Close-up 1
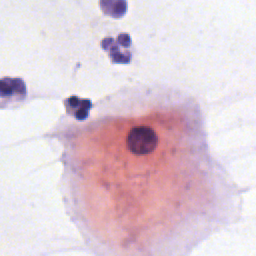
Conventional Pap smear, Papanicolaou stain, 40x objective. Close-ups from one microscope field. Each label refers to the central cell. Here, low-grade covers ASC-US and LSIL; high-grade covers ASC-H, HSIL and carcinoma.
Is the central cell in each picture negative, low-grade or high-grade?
Seen here: negative (NILM).
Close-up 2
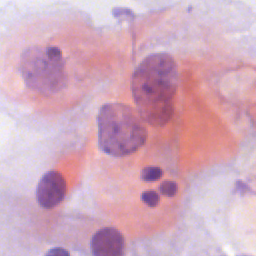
Classified as atypical or low-grade squamous change (ASC-US or LSIL).
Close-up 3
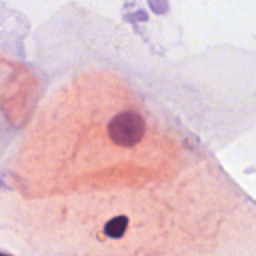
Seen here: negative (NILM).
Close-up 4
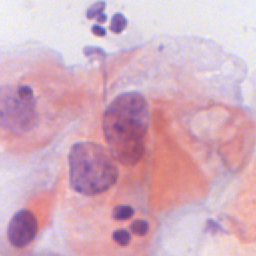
Seen here: atypical or low-grade squamous change (ASC-US or LSIL).